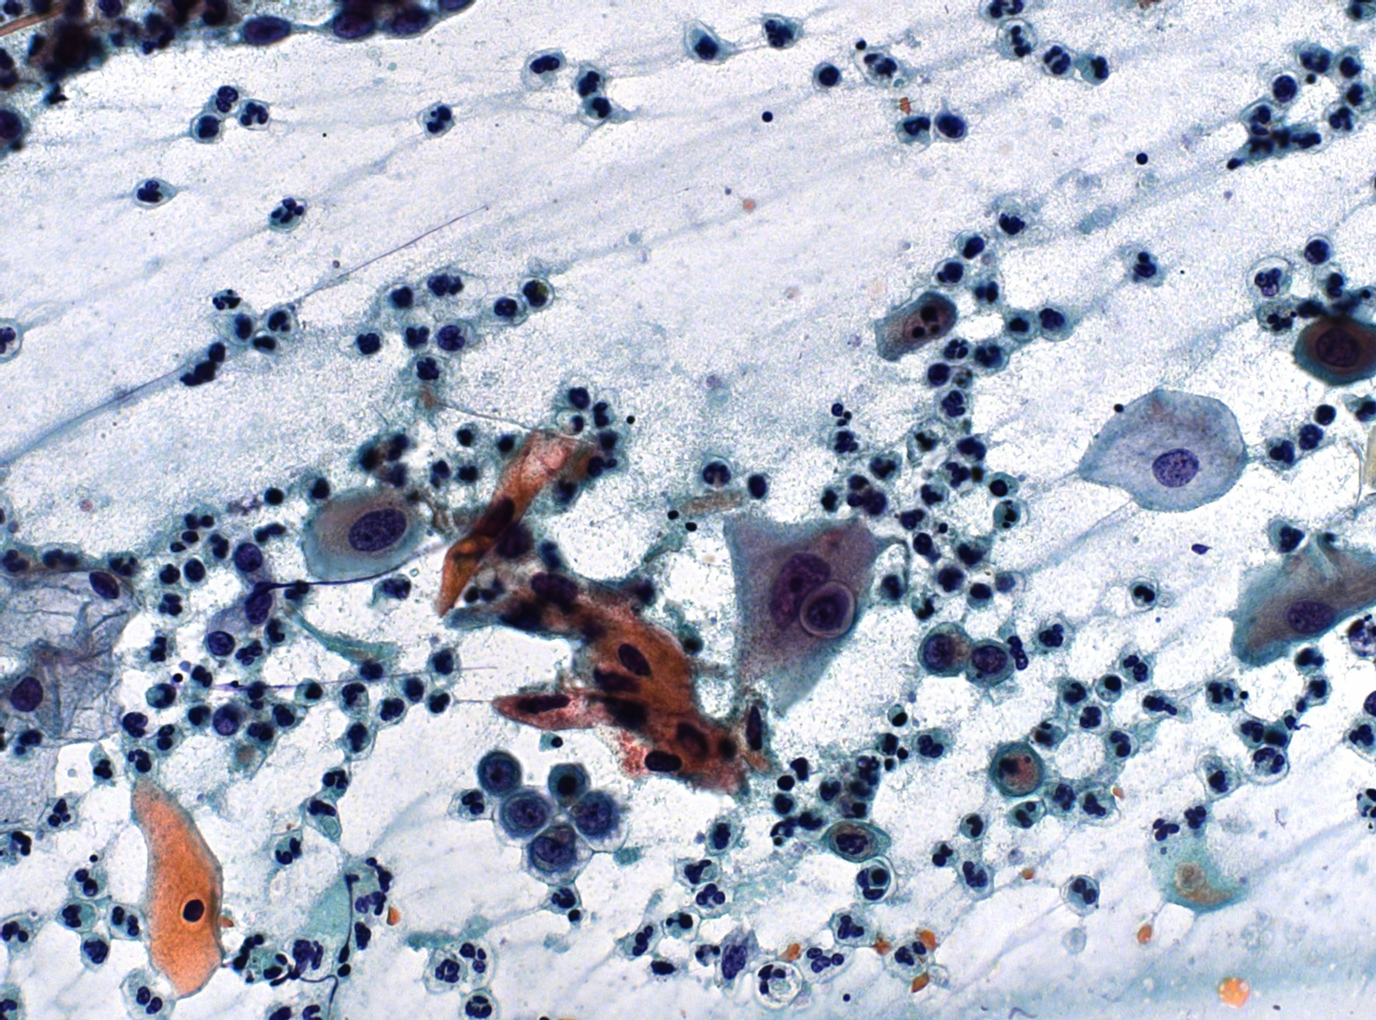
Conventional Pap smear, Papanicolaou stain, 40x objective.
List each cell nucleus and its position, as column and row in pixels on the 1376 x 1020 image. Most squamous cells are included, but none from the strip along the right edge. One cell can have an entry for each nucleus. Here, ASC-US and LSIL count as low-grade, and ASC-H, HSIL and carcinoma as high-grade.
- column 410, row 19: high-grade
- column 353, row 22: high-grade
- column 261, row 29: high-grade
- column 1179, row 470: low-grade
- column 496, row 513: high-grade
- column 380, row 526: high-grade
- column 793, row 581: high-grade
- column 562, row 582: high-grade
- column 833, row 603: high-grade
- column 936, row 651: high-grade
- column 642, row 655: high-grade
- column 994, row 658: high-grade
- column 611, row 677: high-grade
- column 26, row 695: low-grade
- column 542, row 701: high-grade
- column 631, row 712: high-grade
- column 758, row 725: high-grade
- column 694, row 740: high-grade
- column 667, row 758: high-grade
- column 493, row 768: high-grade
- column 569, row 782: high-grade
- column 596, row 804: high-grade
- column 527, row 814: high-grade
- column 562, row 844: high-grade
- column 194, row 909: low-grade
Listed nuclei by grade: 22 high-grade and 3 low-grade.
Highest grade among these cells: high-grade (ASC-H or worse).